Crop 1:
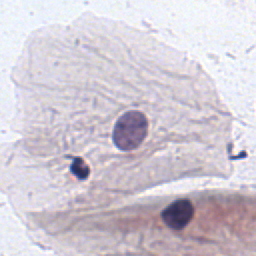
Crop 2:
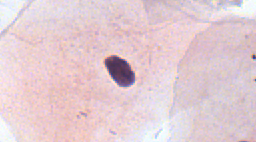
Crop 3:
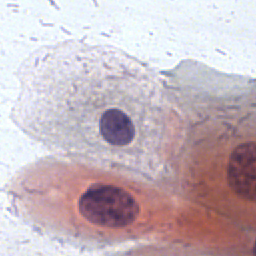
Cervical cytology (conventional smear), Papanicolaou stain.
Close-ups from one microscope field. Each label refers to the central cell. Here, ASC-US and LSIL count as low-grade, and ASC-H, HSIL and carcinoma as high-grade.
Crop 1: negative (NILM)
Crop 2: negative (NILM)
Crop 3: negative (NILM)